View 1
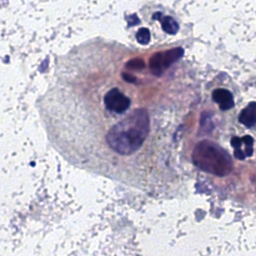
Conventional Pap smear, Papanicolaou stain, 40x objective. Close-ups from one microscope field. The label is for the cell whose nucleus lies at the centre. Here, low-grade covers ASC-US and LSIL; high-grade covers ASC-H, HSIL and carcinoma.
{"grade": "NILM"}
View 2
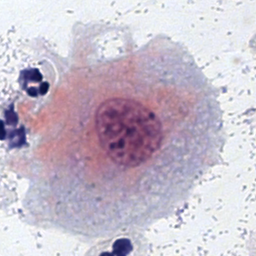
{"grade": "low-grade"}
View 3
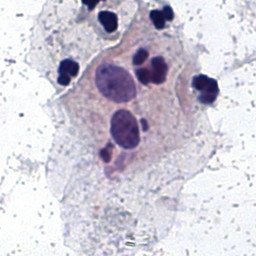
{"grade": "NILM"}
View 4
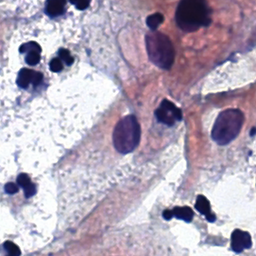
{"grade": "NILM"}
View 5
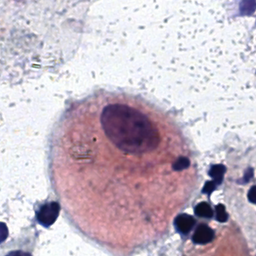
{"grade": "low-grade"}